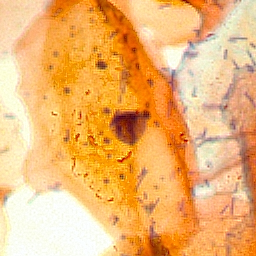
Pap test, conventional preparation, light microscopy.
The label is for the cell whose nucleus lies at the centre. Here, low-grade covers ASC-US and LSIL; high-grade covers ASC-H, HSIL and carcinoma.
Interpretation: negative for intraepithelial lesion or malignancy (NILM).